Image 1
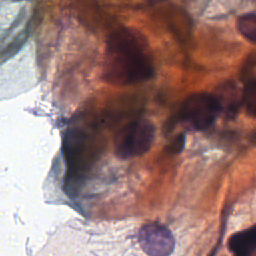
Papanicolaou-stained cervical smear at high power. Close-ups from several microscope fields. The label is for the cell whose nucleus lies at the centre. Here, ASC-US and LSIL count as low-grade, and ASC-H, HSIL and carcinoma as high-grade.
Grade: low-grade
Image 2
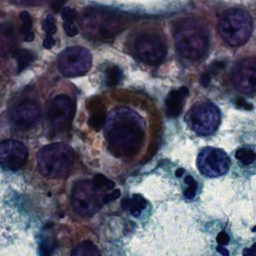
Grade: high-grade
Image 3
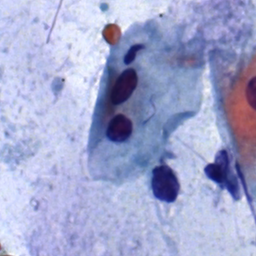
Grade: negative (NILM)